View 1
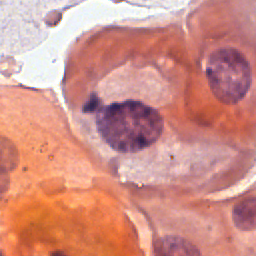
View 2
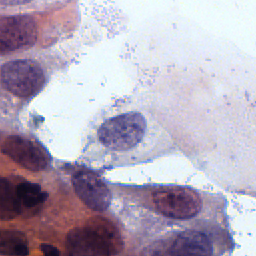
Cervical cytology (conventional smear), Papanicolaou stain.
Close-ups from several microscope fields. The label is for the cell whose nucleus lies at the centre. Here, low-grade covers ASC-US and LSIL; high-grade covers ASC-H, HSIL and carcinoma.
View 1: low-grade (ASC-US or LSIL)
View 2: high-grade